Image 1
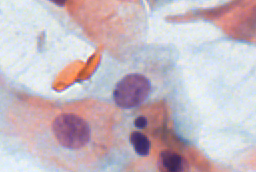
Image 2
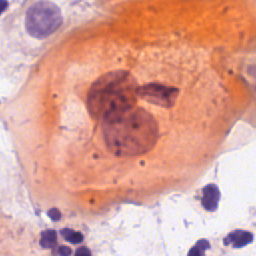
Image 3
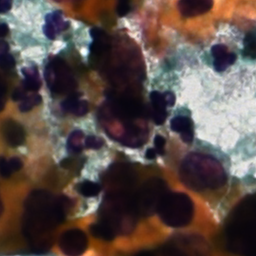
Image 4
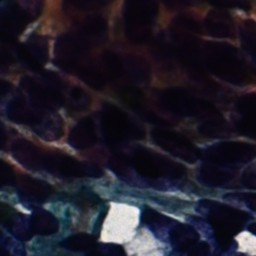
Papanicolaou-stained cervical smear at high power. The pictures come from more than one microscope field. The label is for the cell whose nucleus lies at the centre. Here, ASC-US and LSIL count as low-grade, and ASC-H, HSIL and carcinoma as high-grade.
Image 1: NILM
Image 2: atypical or low-grade squamous change (ASC-US or LSIL)
Image 3: high-grade (ASC-H or worse)
Image 4: high-grade (ASC-H or worse)